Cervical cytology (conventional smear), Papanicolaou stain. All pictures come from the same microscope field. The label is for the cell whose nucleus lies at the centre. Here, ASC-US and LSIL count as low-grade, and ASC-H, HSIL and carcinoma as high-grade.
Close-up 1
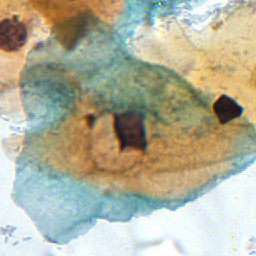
Negative (NILM).
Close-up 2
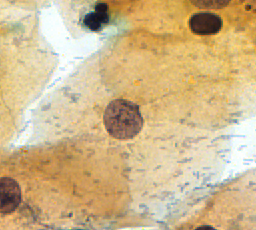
Interpretation: negative (NILM).
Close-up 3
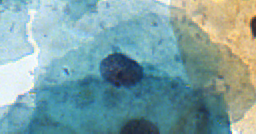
Interpretation: negative (NILM).
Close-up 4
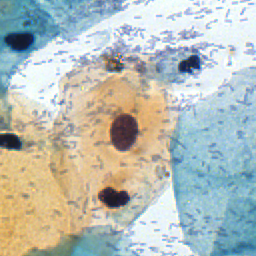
Seen here: negative (NILM).
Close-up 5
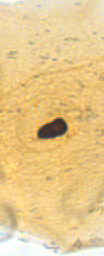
Seen here: negative (NILM).